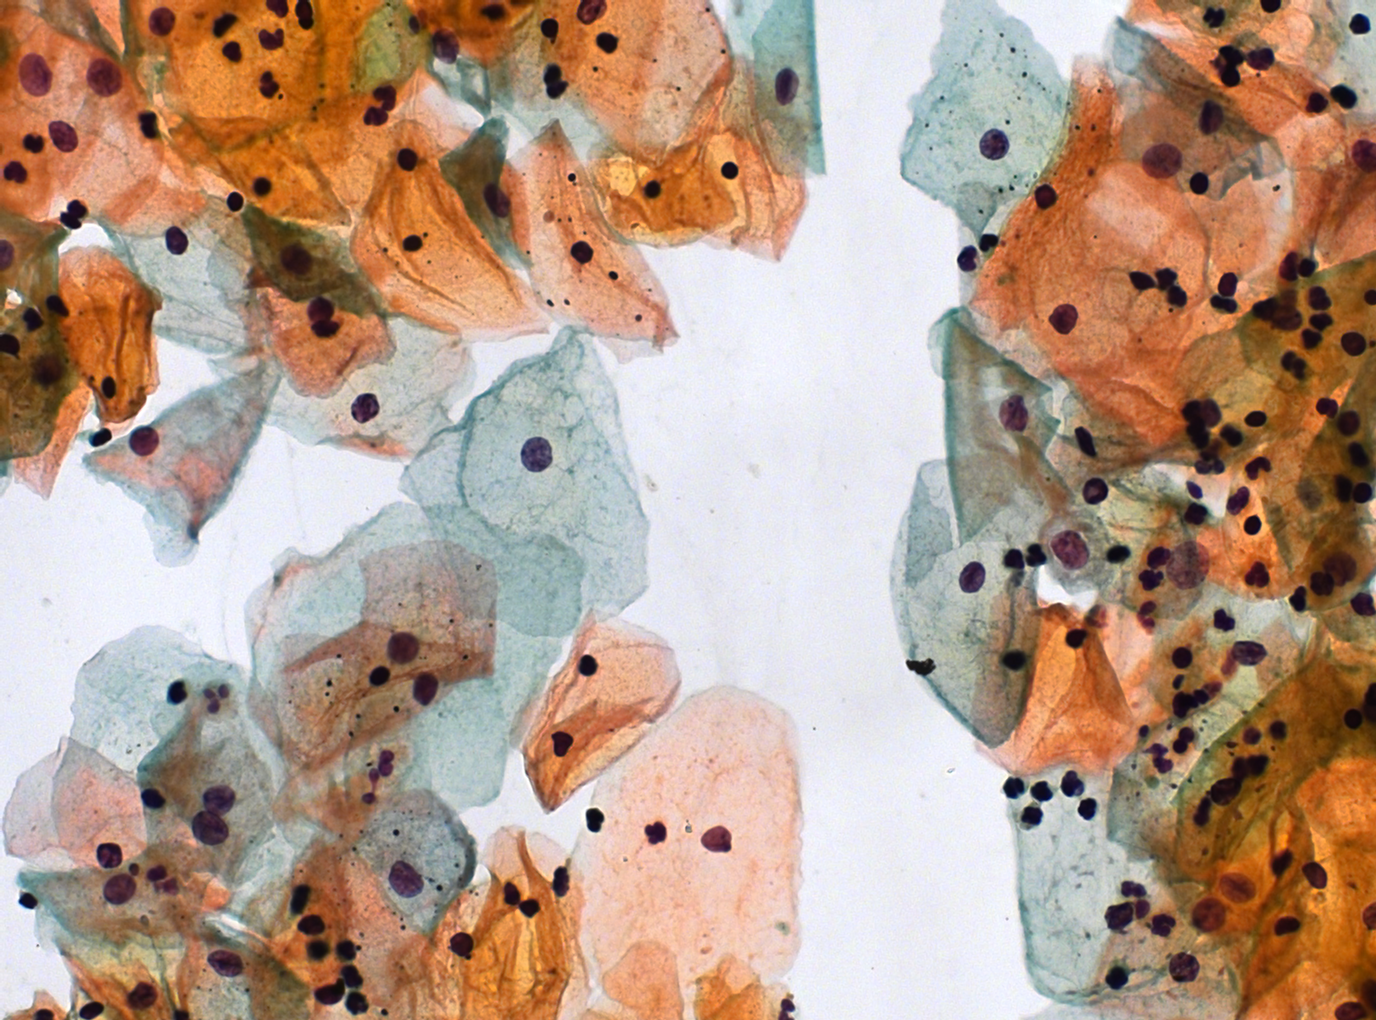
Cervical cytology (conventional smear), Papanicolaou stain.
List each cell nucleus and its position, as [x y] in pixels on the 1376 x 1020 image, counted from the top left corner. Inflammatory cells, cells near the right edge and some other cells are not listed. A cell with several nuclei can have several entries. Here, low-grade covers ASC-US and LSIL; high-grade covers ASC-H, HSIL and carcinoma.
NILM at [589 7]
NILM at [166 21]
NILM at [608 42]
NILM at [444 45]
NILM at [107 64]
NILM at [32 71]
NILM at [777 84]
NILM at [1205 114]
NILM at [64 123]
NILM at [1004 135]
NILM at [407 155]
NILM at [1164 165]
NILM at [734 167]
NILM at [258 188]
NILM at [653 194]
NILM at [502 200]
NILM at [1049 203]
NILM at [179 239]
NILM at [414 247]
NILM at [587 255]
NILM at [303 262]
NILM at [1138 279]
NILM at [322 307]
NILM at [1067 318]
NILM at [109 389]
NILM at [370 400]
NILM at [1010 404]
NILM at [1197 405]
NILM at [1089 439]
NILM at [147 442]
NILM at [537 449]
NILM at [1064 535]
NILM at [1189 565]
NILM at [975 572]
NILM at [1077 641]
NILM at [410 646]
NILM at [1248 649]
NILM at [1010 653]
NILM at [589 660]
NILM at [392 674]
NILM at [430 682]
NILM at [180 690]
NILM at [560 741]
NILM at [1222 789]
NILM at [158 796]
NILM at [224 796]
NILM at [209 831]
NILM at [715 840]
NILM at [115 843]
NILM at [408 876]
NILM at [127 883]
NILM at [514 896]
NILM at [1120 912]
NILM at [314 927]
NILM at [460 938]
NILM at [224 961]
NILM at [1192 970]
NILM at [140 990]
Listed nuclei by grade: 58 NILM.
Highest grade among these cells: NILM.